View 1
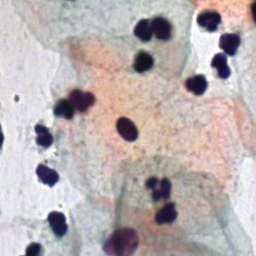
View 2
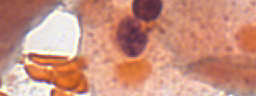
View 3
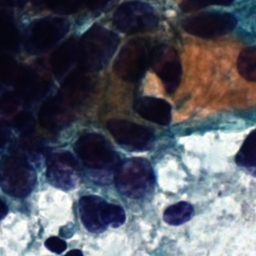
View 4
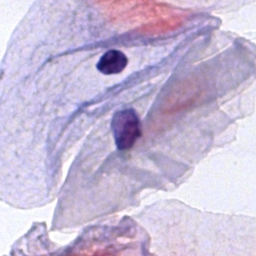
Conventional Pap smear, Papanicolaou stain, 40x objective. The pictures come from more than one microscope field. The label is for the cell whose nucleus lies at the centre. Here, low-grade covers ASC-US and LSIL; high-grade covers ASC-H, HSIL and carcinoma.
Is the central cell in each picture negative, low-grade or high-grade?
View 1: NILM
View 2: NILM
View 3: high-grade squamous abnormality (ASC-H, HSIL or carcinoma)
View 4: NILM